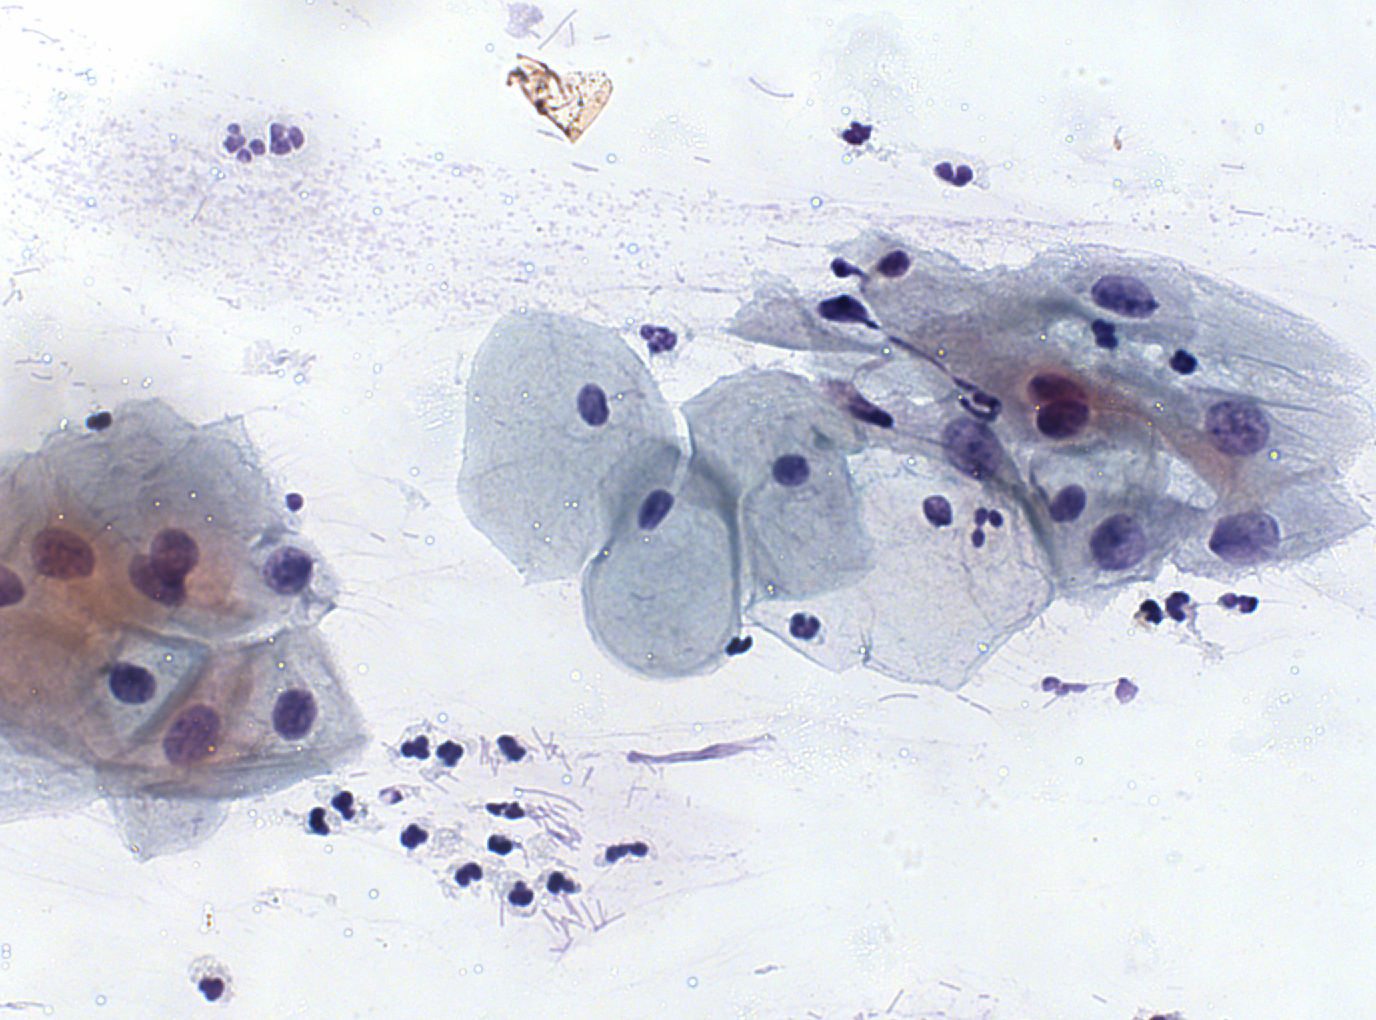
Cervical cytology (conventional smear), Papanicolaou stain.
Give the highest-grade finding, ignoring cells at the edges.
Low-grade range, ASC-US to LSIL.
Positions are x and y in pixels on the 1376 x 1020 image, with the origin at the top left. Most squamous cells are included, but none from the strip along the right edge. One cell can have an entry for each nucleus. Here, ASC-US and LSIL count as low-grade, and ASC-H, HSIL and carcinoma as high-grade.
1. NILM: x=890, y=271
2. Low-grade: x=1127, y=295
3. NILM: x=835, y=307
4. Low-grade: x=1059, y=391
5. NILM: x=594, y=409
6. Low-grade: x=1069, y=419
7. Low-grade: x=1245, y=422
8. Low-grade: x=969, y=450
9. NILM: x=793, y=472
10. NILM: x=1067, y=497
11. NILM: x=935, y=509
12. NILM: x=652, y=517
13. Low-grade: x=1113, y=542
14. Low-grade: x=1239, y=544
15. Low-grade: x=57, y=555
16. Low-grade: x=175, y=555
17. Low-grade: x=292, y=572
18. Low-grade: x=155, y=590
19. Low-grade: x=132, y=674
20. Low-grade: x=290, y=714
21. Low-grade: x=193, y=742
Listed nuclei by grade: 14 low-grade and 7 NILM.